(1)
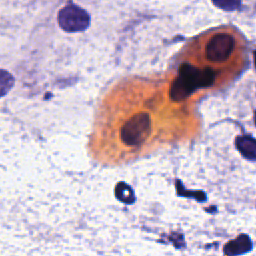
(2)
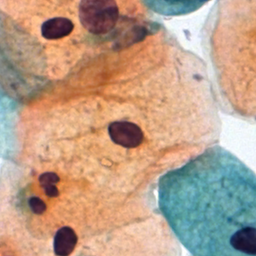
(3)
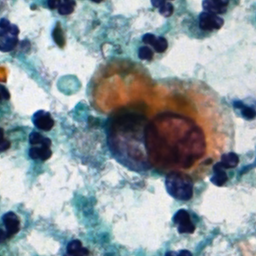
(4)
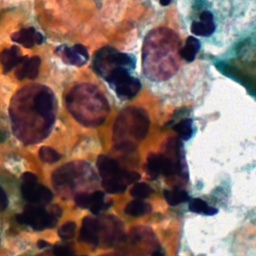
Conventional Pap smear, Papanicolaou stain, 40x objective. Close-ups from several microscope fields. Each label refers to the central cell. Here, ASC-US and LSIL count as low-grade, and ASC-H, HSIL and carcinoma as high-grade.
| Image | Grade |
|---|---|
| 1 | negative (NILM) |
| 2 | negative (NILM) |
| 3 | high-grade range, ASC-H to squamous cell carcinoma |
| 4 | high-grade range, ASC-H to squamous cell carcinoma |